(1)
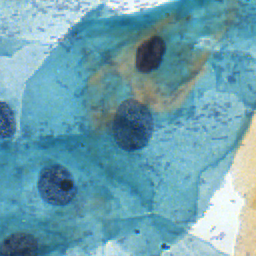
Conventional Pap smear, Papanicolaou stain, 40x objective.
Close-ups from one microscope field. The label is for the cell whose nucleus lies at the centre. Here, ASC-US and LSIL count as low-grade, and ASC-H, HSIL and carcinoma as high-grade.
Read as NILM.
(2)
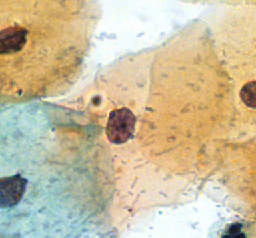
Read as NILM.
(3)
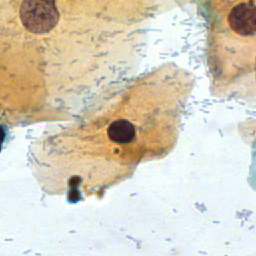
Interpretation: NILM.